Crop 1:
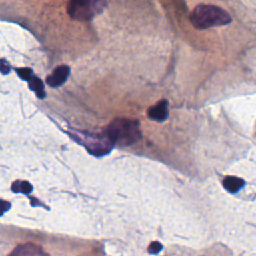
Pap test, conventional preparation, light microscopy.
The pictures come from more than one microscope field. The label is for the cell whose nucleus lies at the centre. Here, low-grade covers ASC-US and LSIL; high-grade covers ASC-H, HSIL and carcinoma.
Grade: negative for intraepithelial lesion or malignancy (NILM)
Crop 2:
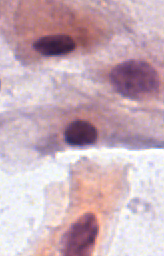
Grade: negative for intraepithelial lesion or malignancy (NILM)
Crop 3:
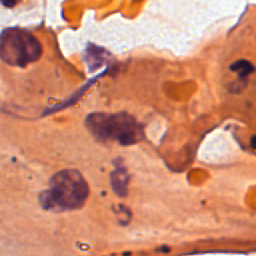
Grade: low-grade (ASC-US or LSIL)
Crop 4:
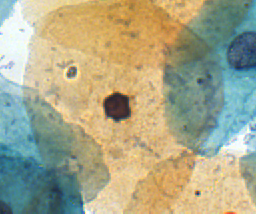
Grade: negative for intraepithelial lesion or malignancy (NILM)